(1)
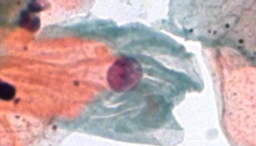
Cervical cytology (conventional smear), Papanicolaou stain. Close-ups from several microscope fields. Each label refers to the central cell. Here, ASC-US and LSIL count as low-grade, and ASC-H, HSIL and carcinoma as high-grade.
Seen here: negative (NILM).
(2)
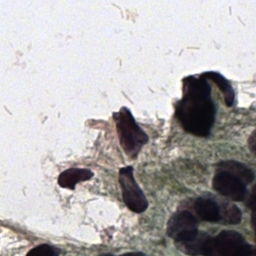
Classified as high-grade squamous abnormality (ASC-H, HSIL or carcinoma).
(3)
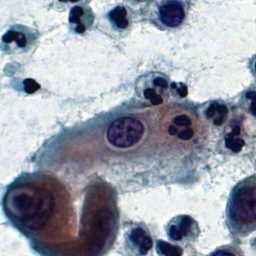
Interpretation: low-grade (ASC-US or LSIL).
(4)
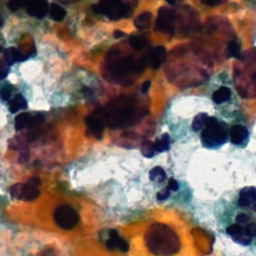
Interpretation: high-grade squamous abnormality (ASC-H, HSIL or carcinoma).
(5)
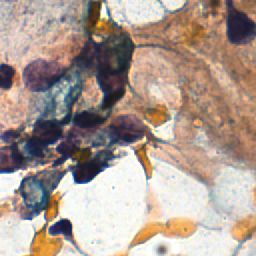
Seen here: negative (NILM).